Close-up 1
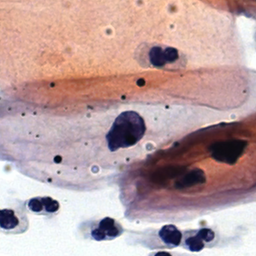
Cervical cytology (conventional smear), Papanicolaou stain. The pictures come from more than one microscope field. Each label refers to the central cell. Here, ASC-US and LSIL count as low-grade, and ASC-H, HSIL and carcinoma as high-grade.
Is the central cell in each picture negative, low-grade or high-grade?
Negative (NILM).
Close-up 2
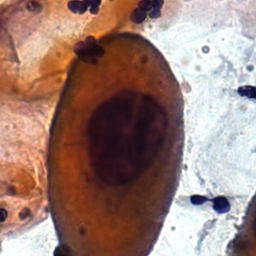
Read as low-grade.
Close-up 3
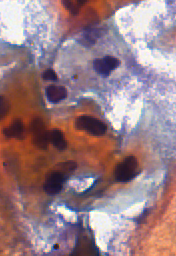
Interpretation: negative (NILM).
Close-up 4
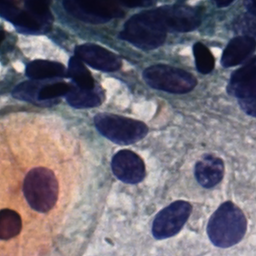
Seen here: high-grade.
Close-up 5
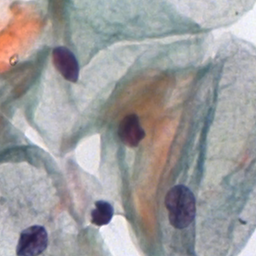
Seen here: negative (NILM).
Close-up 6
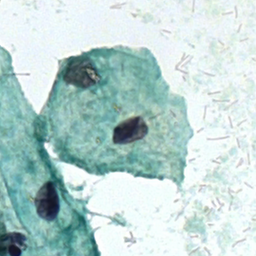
Seen here: negative (NILM).
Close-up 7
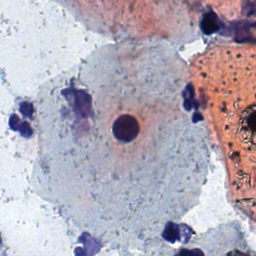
Seen here: negative (NILM).
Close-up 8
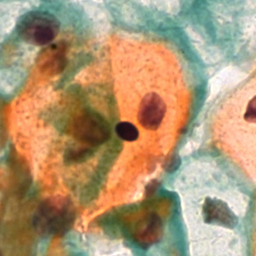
Read as negative (NILM).